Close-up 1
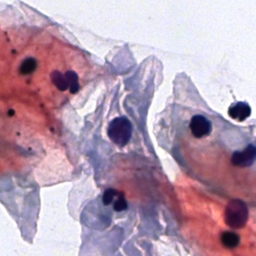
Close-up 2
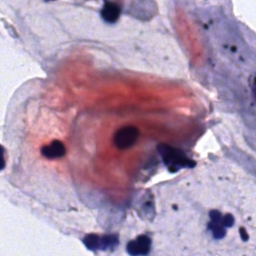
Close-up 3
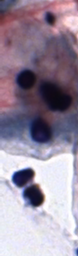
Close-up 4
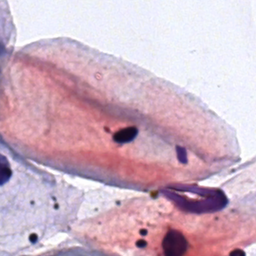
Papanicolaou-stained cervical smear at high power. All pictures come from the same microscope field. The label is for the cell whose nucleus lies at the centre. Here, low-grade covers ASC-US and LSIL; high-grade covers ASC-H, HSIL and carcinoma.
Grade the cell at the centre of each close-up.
Close-up 1: negative for intraepithelial lesion or malignancy (NILM)
Close-up 2: negative for intraepithelial lesion or malignancy (NILM)
Close-up 3: negative for intraepithelial lesion or malignancy (NILM)
Close-up 4: negative for intraepithelial lesion or malignancy (NILM)